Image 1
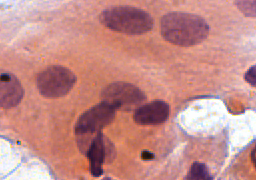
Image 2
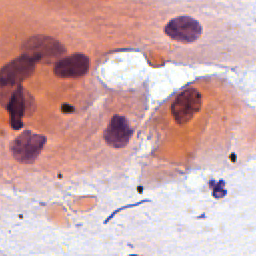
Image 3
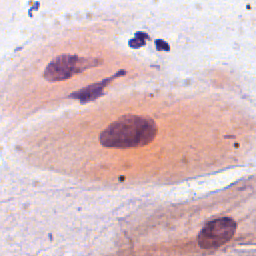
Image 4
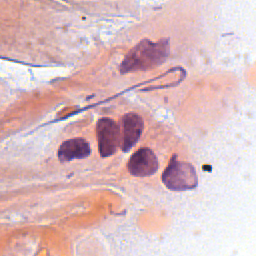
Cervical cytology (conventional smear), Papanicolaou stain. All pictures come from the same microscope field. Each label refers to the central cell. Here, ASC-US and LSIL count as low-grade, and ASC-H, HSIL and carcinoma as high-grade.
Image 1: negative (NILM)
Image 2: negative (NILM)
Image 3: negative (NILM)
Image 4: negative (NILM)